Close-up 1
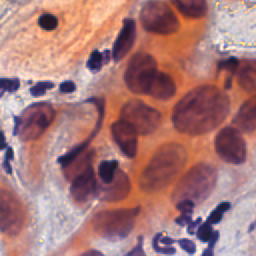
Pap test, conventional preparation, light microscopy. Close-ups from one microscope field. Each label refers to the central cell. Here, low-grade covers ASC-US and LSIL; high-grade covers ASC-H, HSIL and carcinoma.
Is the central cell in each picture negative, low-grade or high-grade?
Interpretation: NILM.
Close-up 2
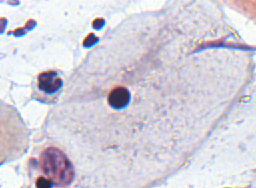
NILM.
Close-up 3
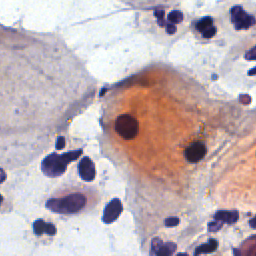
Seen here: NILM.
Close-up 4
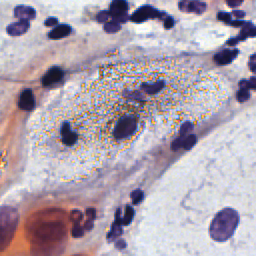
Classified as NILM.
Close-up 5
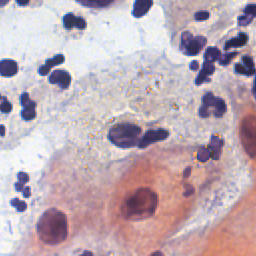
Interpretation: NILM.
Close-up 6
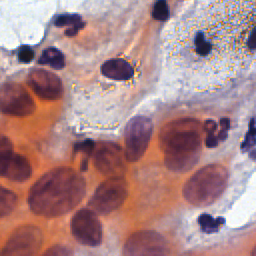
NILM.
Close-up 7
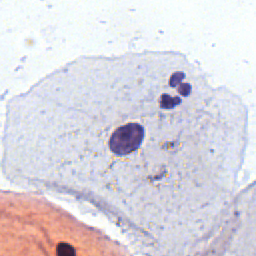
Interpretation: NILM.
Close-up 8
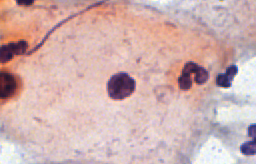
Read as NILM.